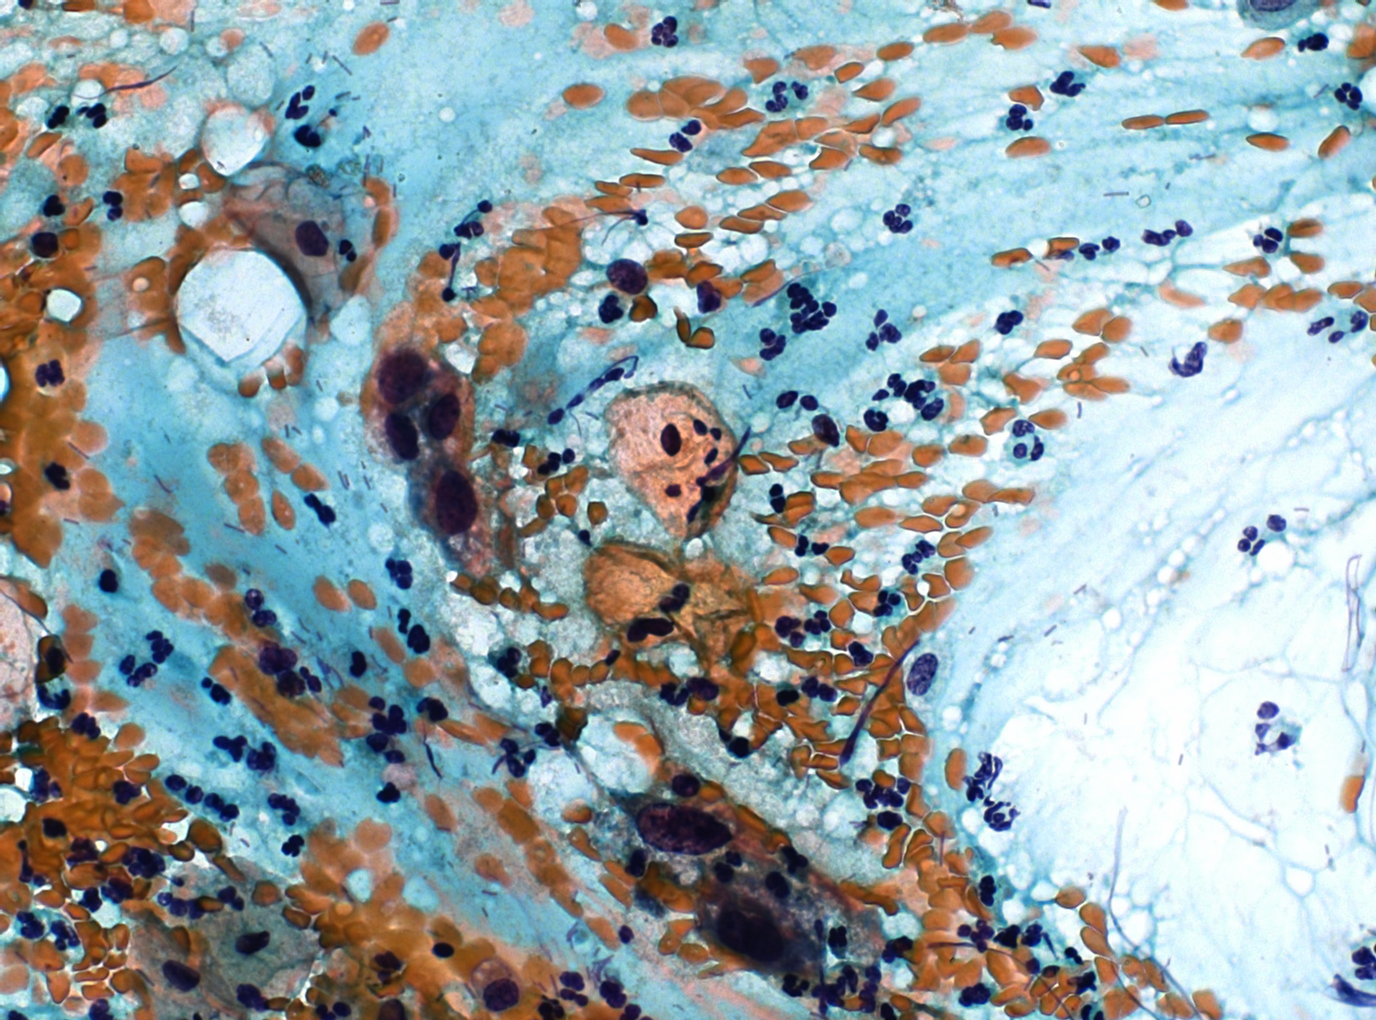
Pap test, conventional preparation, light microscopy.
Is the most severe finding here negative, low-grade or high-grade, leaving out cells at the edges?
High-grade (ASC-H or worse).
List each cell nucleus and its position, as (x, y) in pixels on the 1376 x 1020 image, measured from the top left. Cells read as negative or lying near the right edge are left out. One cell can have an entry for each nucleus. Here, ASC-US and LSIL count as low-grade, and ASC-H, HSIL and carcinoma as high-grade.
- (402, 377): high-grade
- (440, 410): high-grade
- (408, 433): high-grade
- (459, 496): high-grade
- (677, 828): high-grade
- (743, 938): high-grade